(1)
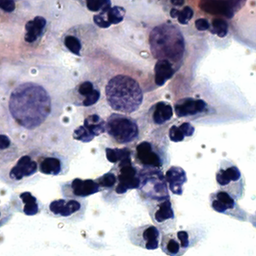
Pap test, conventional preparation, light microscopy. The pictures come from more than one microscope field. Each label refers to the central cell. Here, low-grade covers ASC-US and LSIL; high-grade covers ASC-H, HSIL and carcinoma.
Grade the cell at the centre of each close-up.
Seen here: negative for intraepithelial lesion or malignancy (NILM).
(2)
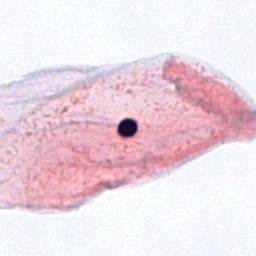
Read as negative for intraepithelial lesion or malignancy (NILM).
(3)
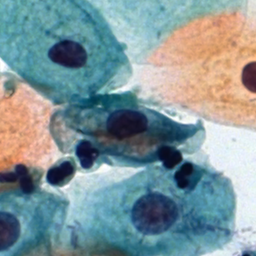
Negative for intraepithelial lesion or malignancy (NILM).
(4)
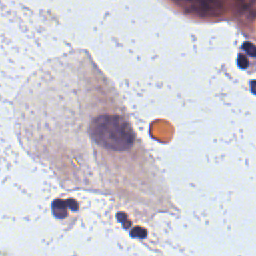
Read as negative for intraepithelial lesion or malignancy (NILM).